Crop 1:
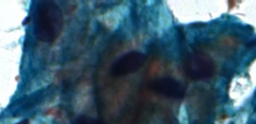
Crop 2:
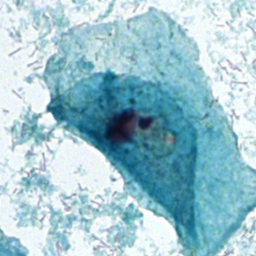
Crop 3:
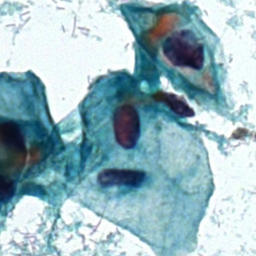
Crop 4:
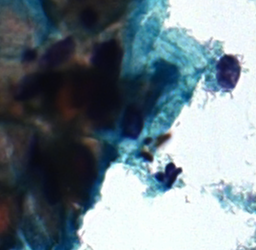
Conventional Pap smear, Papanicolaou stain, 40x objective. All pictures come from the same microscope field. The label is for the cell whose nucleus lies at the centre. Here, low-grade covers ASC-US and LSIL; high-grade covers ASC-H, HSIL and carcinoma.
Crop 1: negative for intraepithelial lesion or malignancy (NILM)
Crop 2: negative for intraepithelial lesion or malignancy (NILM)
Crop 3: negative for intraepithelial lesion or malignancy (NILM)
Crop 4: negative for intraepithelial lesion or malignancy (NILM)